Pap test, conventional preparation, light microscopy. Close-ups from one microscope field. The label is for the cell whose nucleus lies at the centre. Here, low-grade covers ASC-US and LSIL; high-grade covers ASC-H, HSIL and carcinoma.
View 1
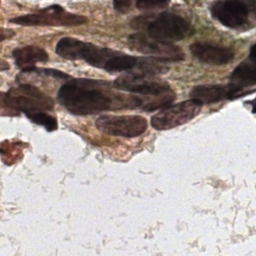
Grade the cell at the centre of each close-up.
Read as high-grade squamous abnormality (ASC-H, HSIL or carcinoma).
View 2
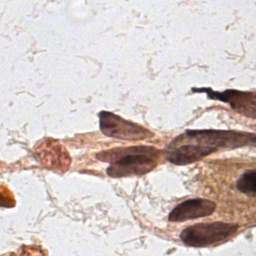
Read as high-grade squamous abnormality (ASC-H, HSIL or carcinoma).
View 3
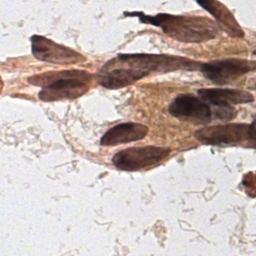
Seen here: high-grade squamous abnormality (ASC-H, HSIL or carcinoma).
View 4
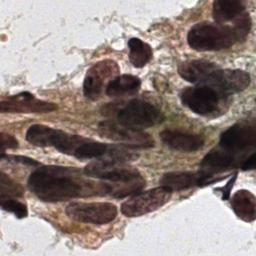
Read as high-grade squamous abnormality (ASC-H, HSIL or carcinoma).
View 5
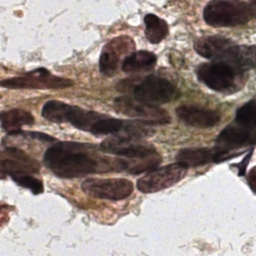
Interpretation: high-grade squamous abnormality (ASC-H, HSIL or carcinoma).
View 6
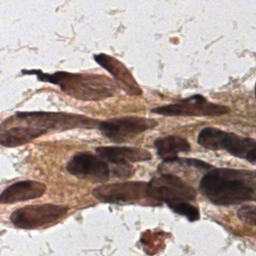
High-grade squamous abnormality (ASC-H, HSIL or carcinoma).